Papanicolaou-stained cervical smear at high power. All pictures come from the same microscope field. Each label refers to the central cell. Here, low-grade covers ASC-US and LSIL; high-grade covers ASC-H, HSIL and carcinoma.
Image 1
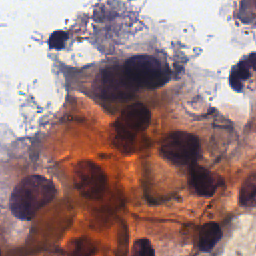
Seen here: low-grade range, ASC-US to LSIL.
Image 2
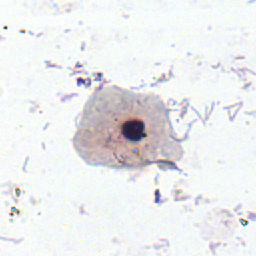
Interpretation: negative (NILM).
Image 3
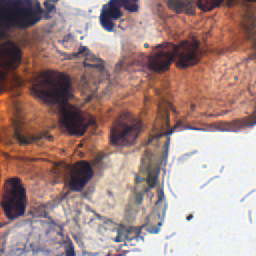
Seen here: low-grade range, ASC-US to LSIL.
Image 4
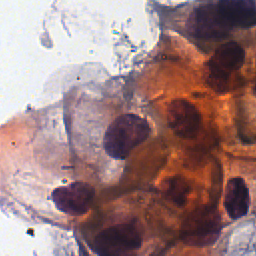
Classified as low-grade range, ASC-US to LSIL.
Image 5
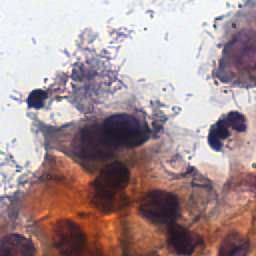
Seen here: low-grade range, ASC-US to LSIL.